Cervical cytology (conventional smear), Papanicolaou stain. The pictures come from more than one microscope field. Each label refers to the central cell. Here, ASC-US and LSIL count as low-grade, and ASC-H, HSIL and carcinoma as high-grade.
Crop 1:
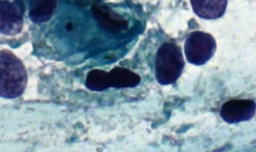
Grade: high-grade squamous abnormality (ASC-H, HSIL or carcinoma)
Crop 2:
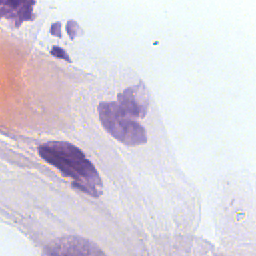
Grade: low-grade range, ASC-US to LSIL
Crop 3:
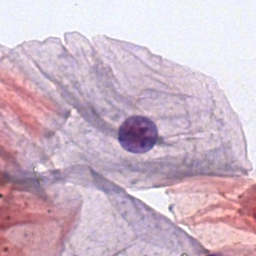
Grade: negative (NILM)